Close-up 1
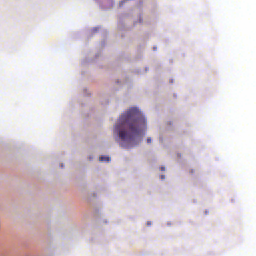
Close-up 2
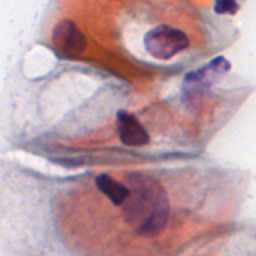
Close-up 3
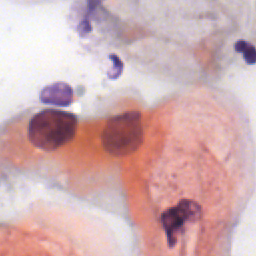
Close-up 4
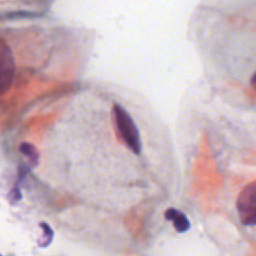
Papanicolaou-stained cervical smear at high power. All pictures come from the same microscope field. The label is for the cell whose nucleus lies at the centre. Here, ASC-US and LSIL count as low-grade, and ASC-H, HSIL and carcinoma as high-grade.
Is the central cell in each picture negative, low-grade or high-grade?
Close-up 1: NILM
Close-up 2: NILM
Close-up 3: low-grade
Close-up 4: NILM